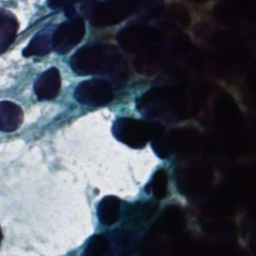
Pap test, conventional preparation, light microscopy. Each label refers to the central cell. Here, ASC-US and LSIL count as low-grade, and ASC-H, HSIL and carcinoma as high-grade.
{"grade": "high-grade"}